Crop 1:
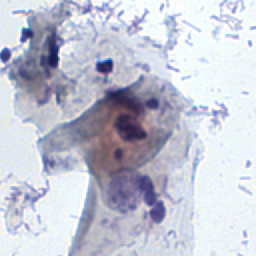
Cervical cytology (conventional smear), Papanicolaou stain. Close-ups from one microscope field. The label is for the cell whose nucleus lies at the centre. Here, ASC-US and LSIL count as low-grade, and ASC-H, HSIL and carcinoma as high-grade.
{"grade": "NILM"}
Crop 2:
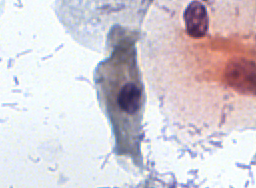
{"grade": "NILM"}